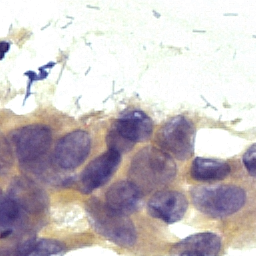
Pap test, conventional preparation, light microscopy.
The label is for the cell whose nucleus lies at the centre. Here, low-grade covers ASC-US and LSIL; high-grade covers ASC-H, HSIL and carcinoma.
Seen here: negative (NILM).